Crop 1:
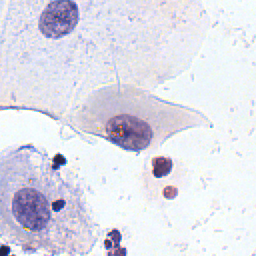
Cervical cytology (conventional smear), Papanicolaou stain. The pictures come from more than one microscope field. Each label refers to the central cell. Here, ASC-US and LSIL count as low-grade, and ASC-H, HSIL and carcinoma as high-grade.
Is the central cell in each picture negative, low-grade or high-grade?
Classified as negative (NILM).
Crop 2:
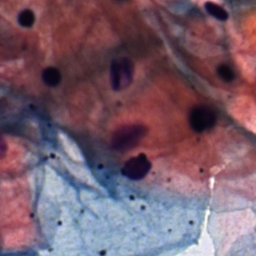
Negative (NILM).
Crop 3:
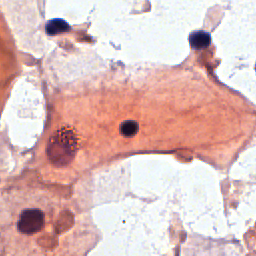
Seen here: negative (NILM).
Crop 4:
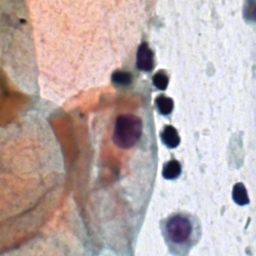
Classified as negative (NILM).
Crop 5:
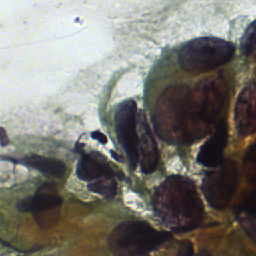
Interpretation: high-grade (ASC-H or worse).
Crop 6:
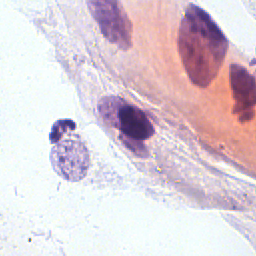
Interpretation: low-grade (ASC-US or LSIL).
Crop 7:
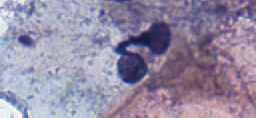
Classified as negative (NILM).
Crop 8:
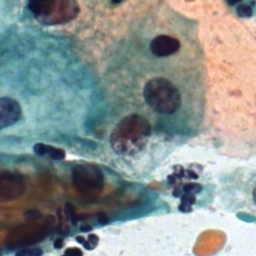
Seen here: negative (NILM).